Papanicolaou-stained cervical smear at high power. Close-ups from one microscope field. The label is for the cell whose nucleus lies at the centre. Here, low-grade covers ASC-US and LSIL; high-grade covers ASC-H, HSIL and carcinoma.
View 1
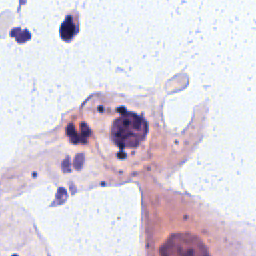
Low-grade (ASC-US or LSIL).
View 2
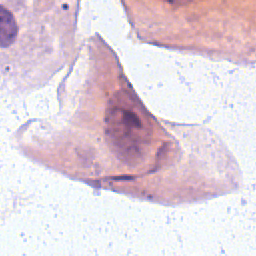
Seen here: low-grade (ASC-US or LSIL).
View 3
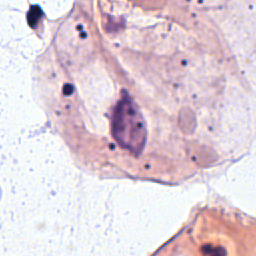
Classified as low-grade (ASC-US or LSIL).
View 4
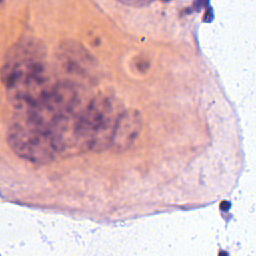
Low-grade (ASC-US or LSIL).